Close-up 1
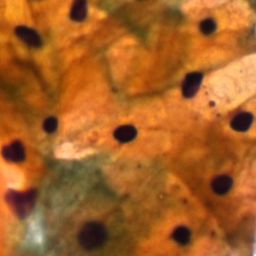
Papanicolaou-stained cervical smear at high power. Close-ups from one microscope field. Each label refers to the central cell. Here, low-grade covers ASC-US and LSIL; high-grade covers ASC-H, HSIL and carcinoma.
Grade: NILM
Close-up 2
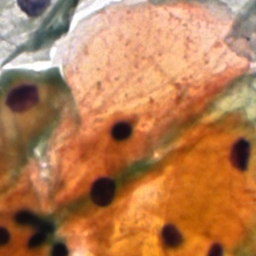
Grade: NILM
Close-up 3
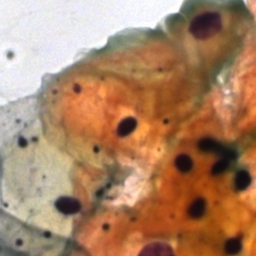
Grade: NILM